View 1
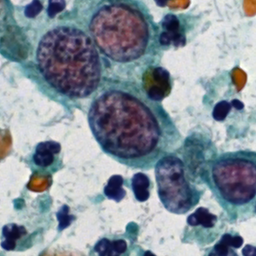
Conventional Pap smear, Papanicolaou stain, 40x objective.
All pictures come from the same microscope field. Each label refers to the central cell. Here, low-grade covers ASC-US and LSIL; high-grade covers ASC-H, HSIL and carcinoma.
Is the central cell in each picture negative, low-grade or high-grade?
Seen here: high-grade squamous abnormality (ASC-H, HSIL or carcinoma).
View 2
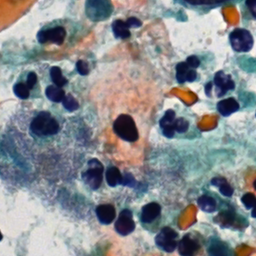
Classified as atypical or low-grade squamous change (ASC-US or LSIL).
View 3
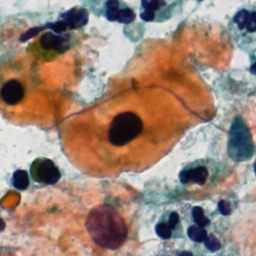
Seen here: atypical or low-grade squamous change (ASC-US or LSIL).
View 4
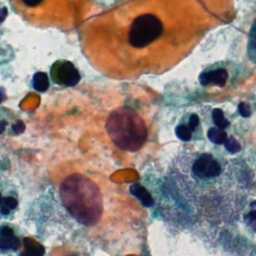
Interpretation: atypical or low-grade squamous change (ASC-US or LSIL).
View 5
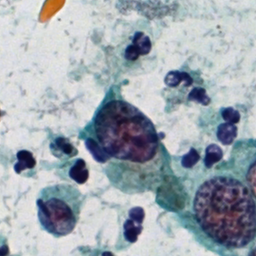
Seen here: high-grade squamous abnormality (ASC-H, HSIL or carcinoma).
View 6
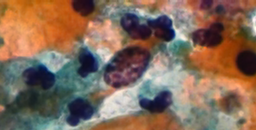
High-grade squamous abnormality (ASC-H, HSIL or carcinoma).